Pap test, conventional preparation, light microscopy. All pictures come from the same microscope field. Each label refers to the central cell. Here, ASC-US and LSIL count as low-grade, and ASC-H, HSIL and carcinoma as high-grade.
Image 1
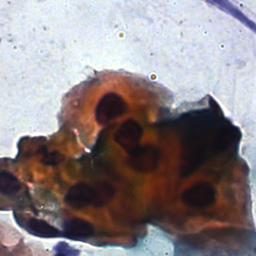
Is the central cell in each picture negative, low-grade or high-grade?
Seen here: atypical or low-grade squamous change (ASC-US or LSIL).
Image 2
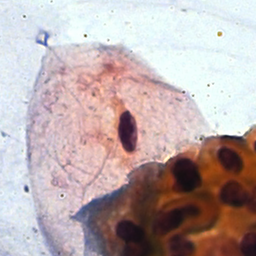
Seen here: atypical or low-grade squamous change (ASC-US or LSIL).
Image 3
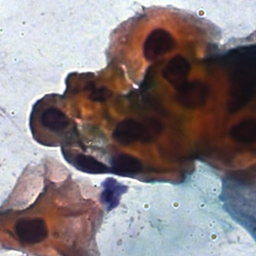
Interpretation: atypical or low-grade squamous change (ASC-US or LSIL).